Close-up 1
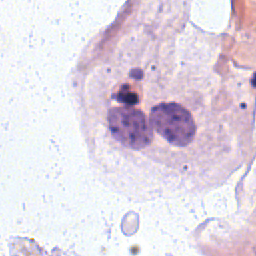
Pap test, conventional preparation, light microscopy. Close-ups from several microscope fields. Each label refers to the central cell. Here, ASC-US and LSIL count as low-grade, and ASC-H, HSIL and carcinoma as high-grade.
Seen here: low-grade range, ASC-US to LSIL.
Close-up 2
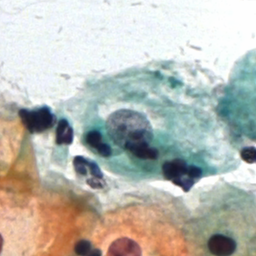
Negative (NILM).
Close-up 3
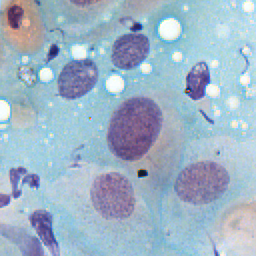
Classified as high-grade.
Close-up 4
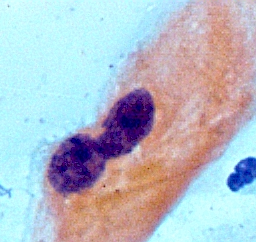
Interpretation: low-grade range, ASC-US to LSIL.
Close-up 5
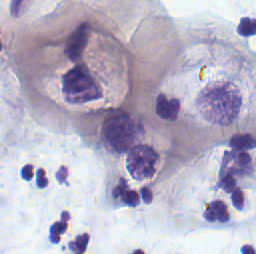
Seen here: low-grade range, ASC-US to LSIL.